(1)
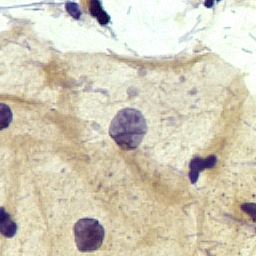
Cervical cytology (conventional smear), Papanicolaou stain.
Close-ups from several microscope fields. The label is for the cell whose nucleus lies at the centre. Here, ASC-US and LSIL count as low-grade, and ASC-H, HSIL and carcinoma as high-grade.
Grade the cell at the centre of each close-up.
Interpretation: NILM.
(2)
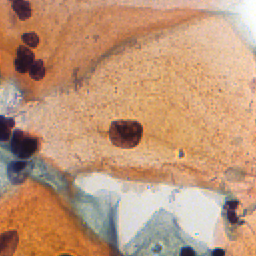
Classified as NILM.
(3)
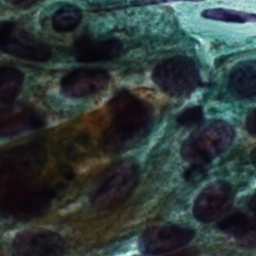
Classified as high-grade (ASC-H or worse).
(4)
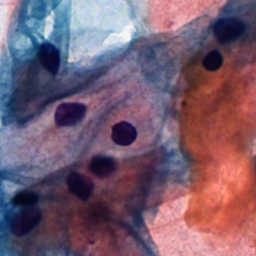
NILM.